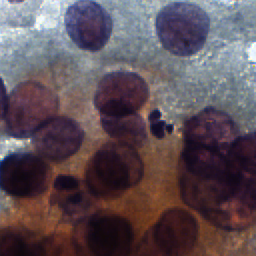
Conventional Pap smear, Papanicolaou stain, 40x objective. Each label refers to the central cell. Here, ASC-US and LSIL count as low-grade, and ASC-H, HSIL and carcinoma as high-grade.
Grade: high-grade (ASC-H or worse)